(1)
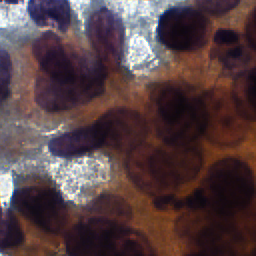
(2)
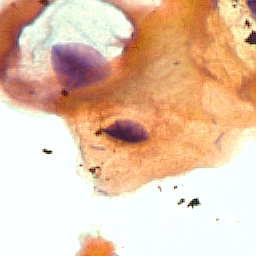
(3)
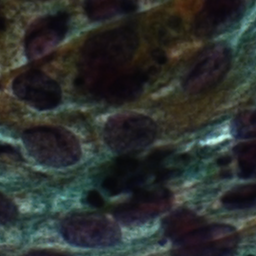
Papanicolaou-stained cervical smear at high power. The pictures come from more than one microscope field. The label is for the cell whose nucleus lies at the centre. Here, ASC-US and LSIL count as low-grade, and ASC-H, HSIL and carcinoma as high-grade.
Image 1: high-grade (ASC-H or worse)
Image 2: NILM
Image 3: high-grade (ASC-H or worse)